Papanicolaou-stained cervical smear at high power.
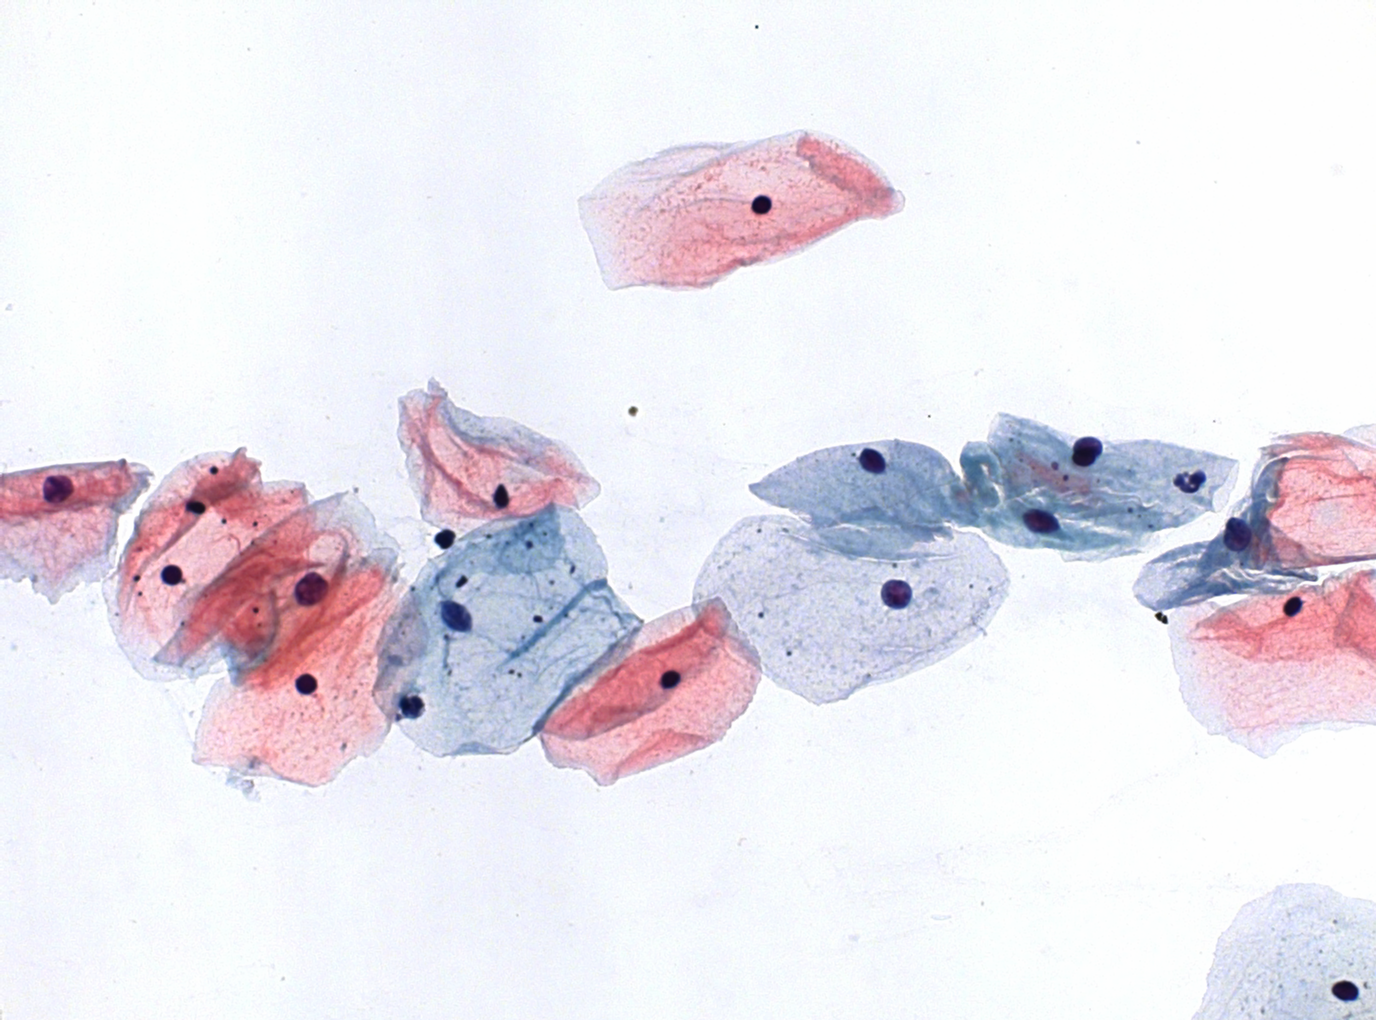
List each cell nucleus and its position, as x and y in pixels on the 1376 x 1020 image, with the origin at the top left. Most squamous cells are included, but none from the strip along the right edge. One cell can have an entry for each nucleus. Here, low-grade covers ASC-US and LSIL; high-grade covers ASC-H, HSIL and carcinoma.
- x=762, y=205: NILM
- x=1090, y=445: NILM
- x=1084, y=454: NILM
- x=874, y=459: NILM
- x=59, y=488: NILM
- x=503, y=497: NILM
- x=1040, y=520: NILM
- x=1240, y=533: NILM
- x=173, y=575: NILM
- x=313, y=587: NILM
- x=899, y=595: NILM
- x=454, y=612: NILM
- x=670, y=676: NILM
- x=307, y=682: NILM
Most severe finding listed: negative (NILM).